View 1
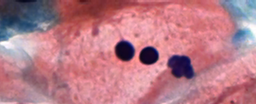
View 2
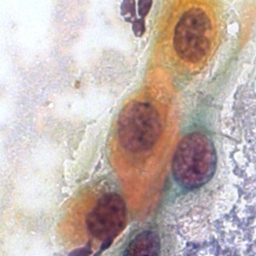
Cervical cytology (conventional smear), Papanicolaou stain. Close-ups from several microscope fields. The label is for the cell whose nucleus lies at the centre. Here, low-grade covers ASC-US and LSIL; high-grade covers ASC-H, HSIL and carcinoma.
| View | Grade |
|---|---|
| 1 | negative for intraepithelial lesion or malignancy (NILM) |
| 2 | negative for intraepithelial lesion or malignancy (NILM) |